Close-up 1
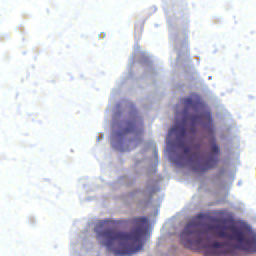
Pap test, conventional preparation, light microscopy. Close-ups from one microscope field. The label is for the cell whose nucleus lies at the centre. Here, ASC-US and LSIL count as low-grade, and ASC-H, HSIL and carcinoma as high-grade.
{"grade": "low-grade"}
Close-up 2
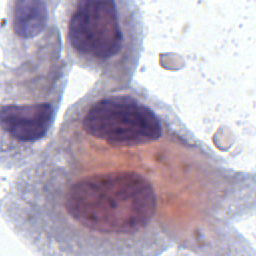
{"grade": "low-grade"}
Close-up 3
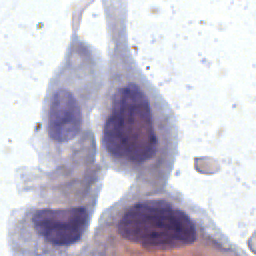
{"grade": "low-grade"}